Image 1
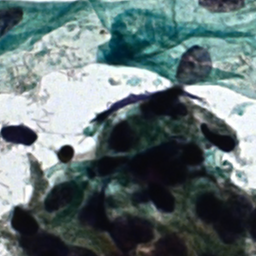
Papanicolaou-stained cervical smear at high power.
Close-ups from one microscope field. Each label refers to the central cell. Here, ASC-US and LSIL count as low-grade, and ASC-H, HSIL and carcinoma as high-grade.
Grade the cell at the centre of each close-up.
Read as high-grade range, ASC-H to squamous cell carcinoma.
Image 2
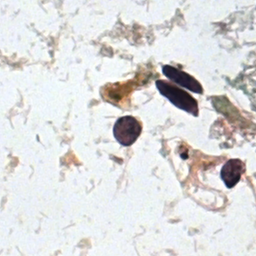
High-grade range, ASC-H to squamous cell carcinoma.